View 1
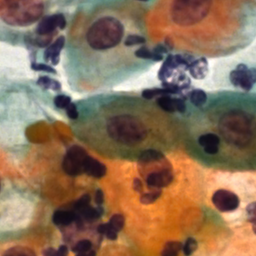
Conventional Pap smear, Papanicolaou stain, 40x objective.
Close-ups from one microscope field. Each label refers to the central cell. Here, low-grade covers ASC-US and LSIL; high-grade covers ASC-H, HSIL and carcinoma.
Read as negative (NILM).
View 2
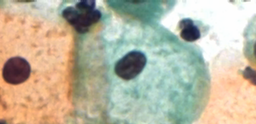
Interpretation: negative (NILM).
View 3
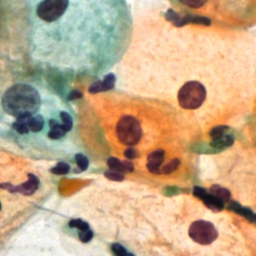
Seen here: negative (NILM).
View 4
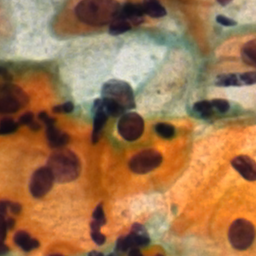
Seen here: negative (NILM).